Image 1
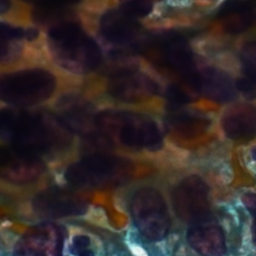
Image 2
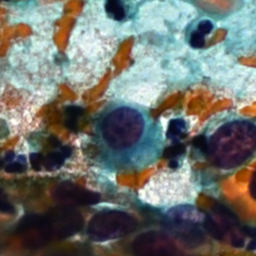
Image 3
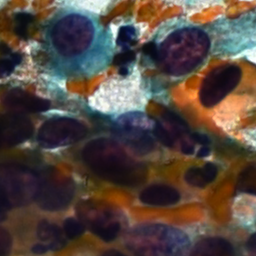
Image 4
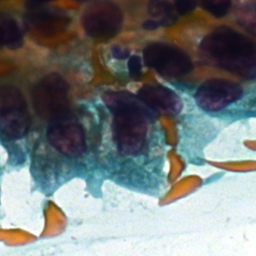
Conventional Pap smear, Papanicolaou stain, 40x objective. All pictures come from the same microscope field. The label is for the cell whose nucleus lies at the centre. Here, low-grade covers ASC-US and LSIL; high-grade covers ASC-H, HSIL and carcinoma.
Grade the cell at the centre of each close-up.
Image 1: high-grade (ASC-H or worse)
Image 2: high-grade (ASC-H or worse)
Image 3: high-grade (ASC-H or worse)
Image 4: high-grade (ASC-H or worse)